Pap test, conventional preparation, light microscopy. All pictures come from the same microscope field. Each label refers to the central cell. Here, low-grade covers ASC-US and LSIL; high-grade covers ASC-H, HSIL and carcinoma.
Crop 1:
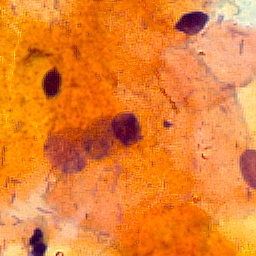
NILM.
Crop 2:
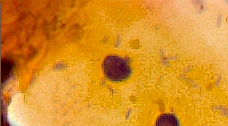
Seen here: NILM.
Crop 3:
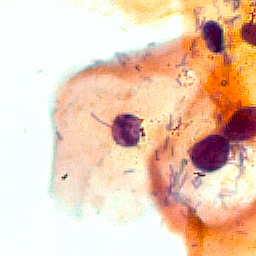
Read as NILM.